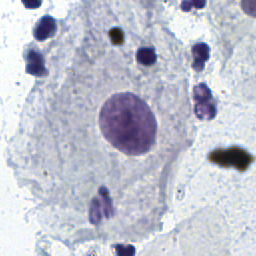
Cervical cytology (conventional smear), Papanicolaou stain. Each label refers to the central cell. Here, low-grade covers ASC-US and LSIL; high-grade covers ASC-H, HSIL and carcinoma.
Seen here: low-grade range, ASC-US to LSIL.